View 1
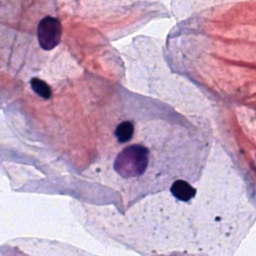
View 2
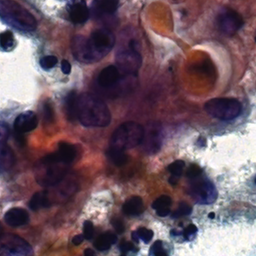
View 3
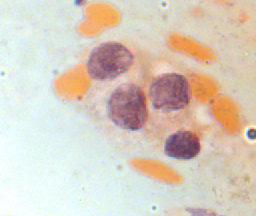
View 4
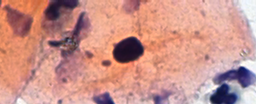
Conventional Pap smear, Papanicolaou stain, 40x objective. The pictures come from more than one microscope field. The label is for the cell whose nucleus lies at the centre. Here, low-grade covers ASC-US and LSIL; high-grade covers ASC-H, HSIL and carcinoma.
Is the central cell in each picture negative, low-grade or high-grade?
View 1: negative (NILM)
View 2: high-grade range, ASC-H to squamous cell carcinoma
View 3: negative (NILM)
View 4: low-grade